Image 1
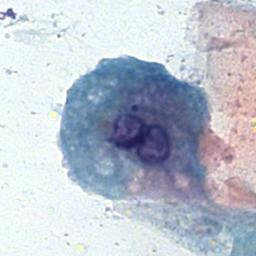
Pap test, conventional preparation, light microscopy.
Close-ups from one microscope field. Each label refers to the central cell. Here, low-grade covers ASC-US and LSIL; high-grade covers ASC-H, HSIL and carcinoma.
Grade: low-grade range, ASC-US to LSIL
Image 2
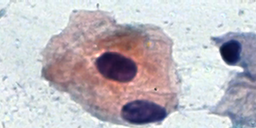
Grade: low-grade range, ASC-US to LSIL